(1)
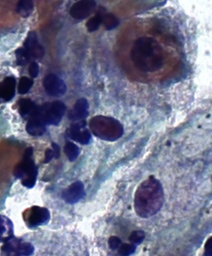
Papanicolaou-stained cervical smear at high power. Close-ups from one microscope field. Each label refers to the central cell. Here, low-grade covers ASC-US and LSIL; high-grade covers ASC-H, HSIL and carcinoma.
{"grade": "NILM"}
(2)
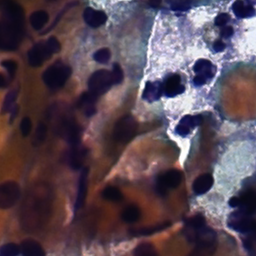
{"grade": "NILM"}
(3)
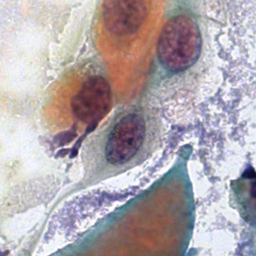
{"grade": "NILM"}